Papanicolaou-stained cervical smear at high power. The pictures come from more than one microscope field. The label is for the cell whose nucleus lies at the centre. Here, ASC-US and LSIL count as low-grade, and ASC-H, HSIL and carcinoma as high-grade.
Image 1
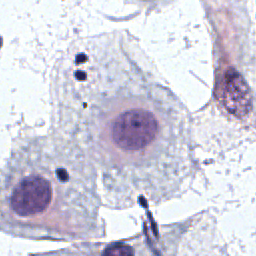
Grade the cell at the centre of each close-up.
Interpretation: negative for intraepithelial lesion or malignancy (NILM).
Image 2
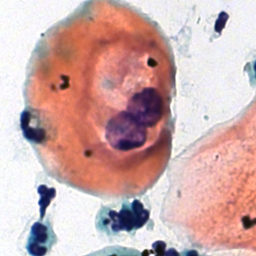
Read as low-grade (ASC-US or LSIL).
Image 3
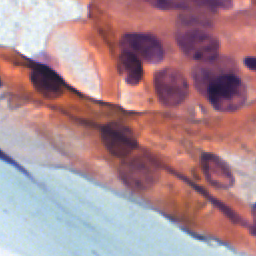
Read as negative for intraepithelial lesion or malignancy (NILM).
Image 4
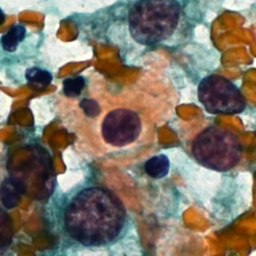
Classified as negative for intraepithelial lesion or malignancy (NILM).
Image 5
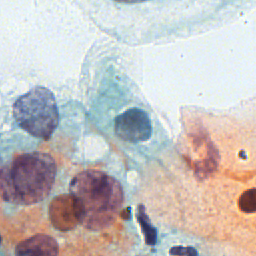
Read as negative for intraepithelial lesion or malignancy (NILM).
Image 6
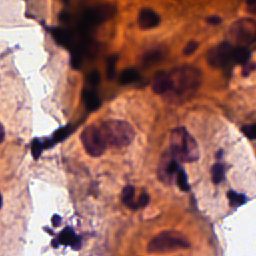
Read as negative for intraepithelial lesion or malignancy (NILM).
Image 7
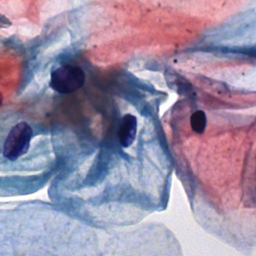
Seen here: negative for intraepithelial lesion or malignancy (NILM).
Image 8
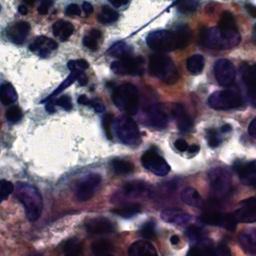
Interpretation: high-grade squamous abnormality (ASC-H, HSIL or carcinoma).